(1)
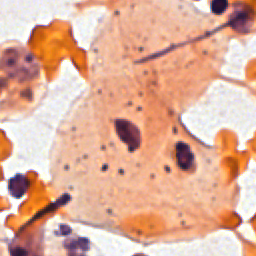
Cervical cytology (conventional smear), Papanicolaou stain.
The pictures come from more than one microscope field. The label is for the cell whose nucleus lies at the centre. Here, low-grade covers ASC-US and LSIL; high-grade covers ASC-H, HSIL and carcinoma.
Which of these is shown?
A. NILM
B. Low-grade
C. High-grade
A. NILM
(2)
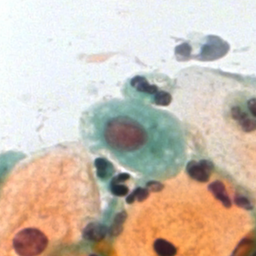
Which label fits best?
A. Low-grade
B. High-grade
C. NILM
C. NILM
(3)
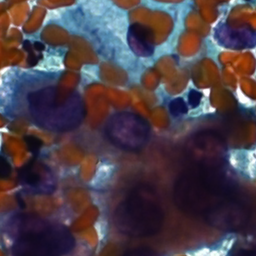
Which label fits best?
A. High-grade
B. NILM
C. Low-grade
A. High-grade